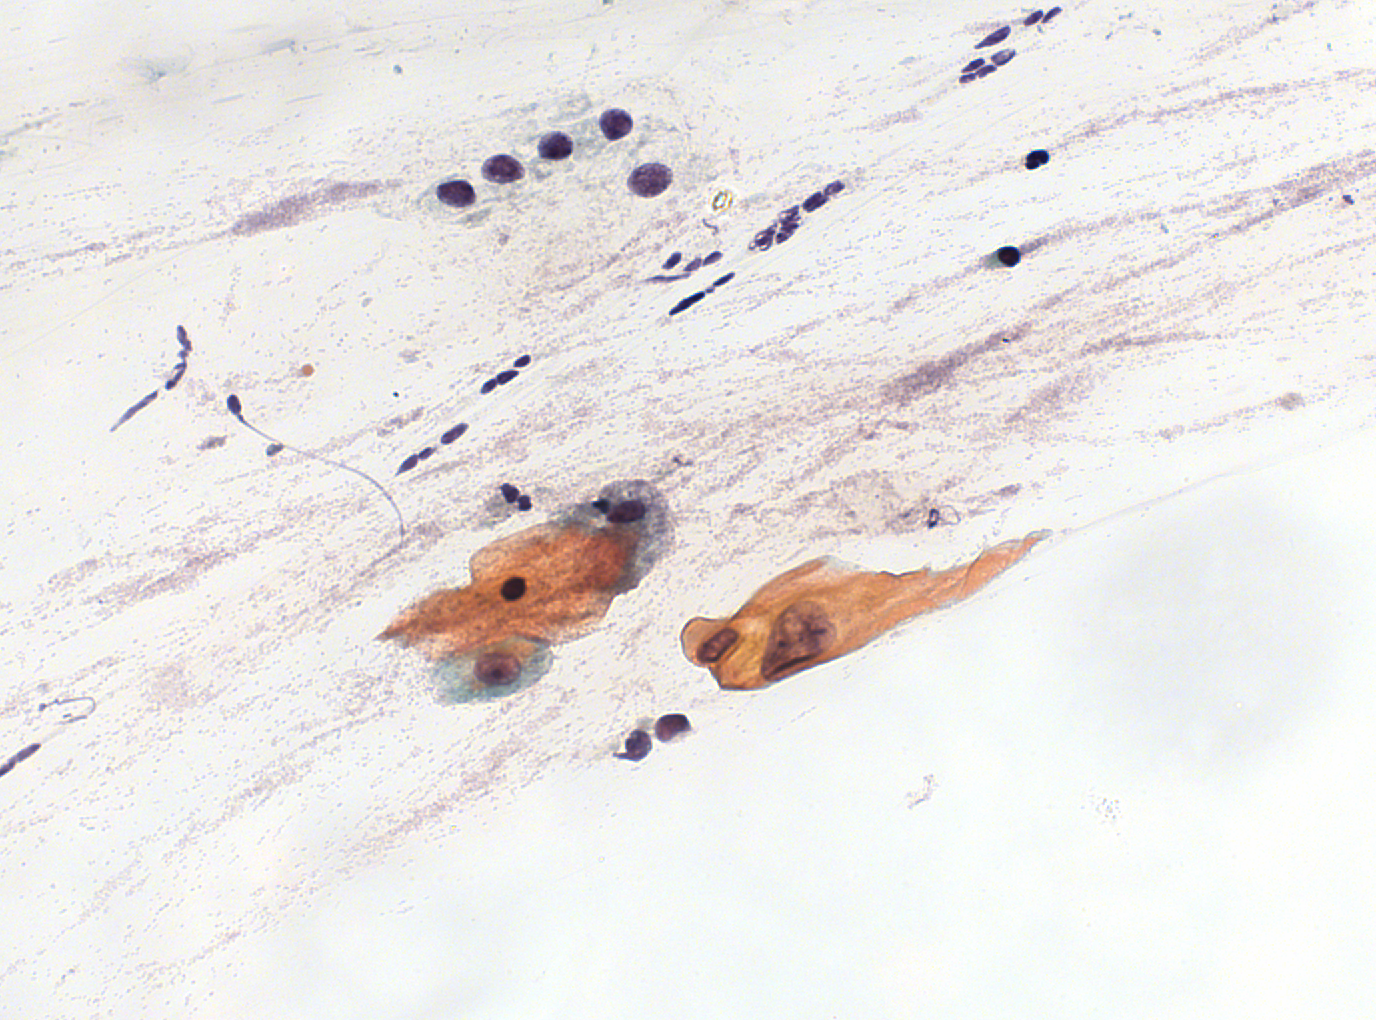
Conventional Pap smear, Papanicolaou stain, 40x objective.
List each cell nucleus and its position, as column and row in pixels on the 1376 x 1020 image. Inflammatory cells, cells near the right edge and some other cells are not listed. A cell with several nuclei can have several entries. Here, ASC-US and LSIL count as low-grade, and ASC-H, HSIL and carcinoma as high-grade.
Low-grade: column 795, row 635; column 714, row 645
Negative (NILM): column 632, row 509; column 512, row 582; column 509, row 664
Listed nuclei by grade: 3 NILM and 2 low-grade.
Most severe finding listed: low-grade (ASC-US or LSIL).